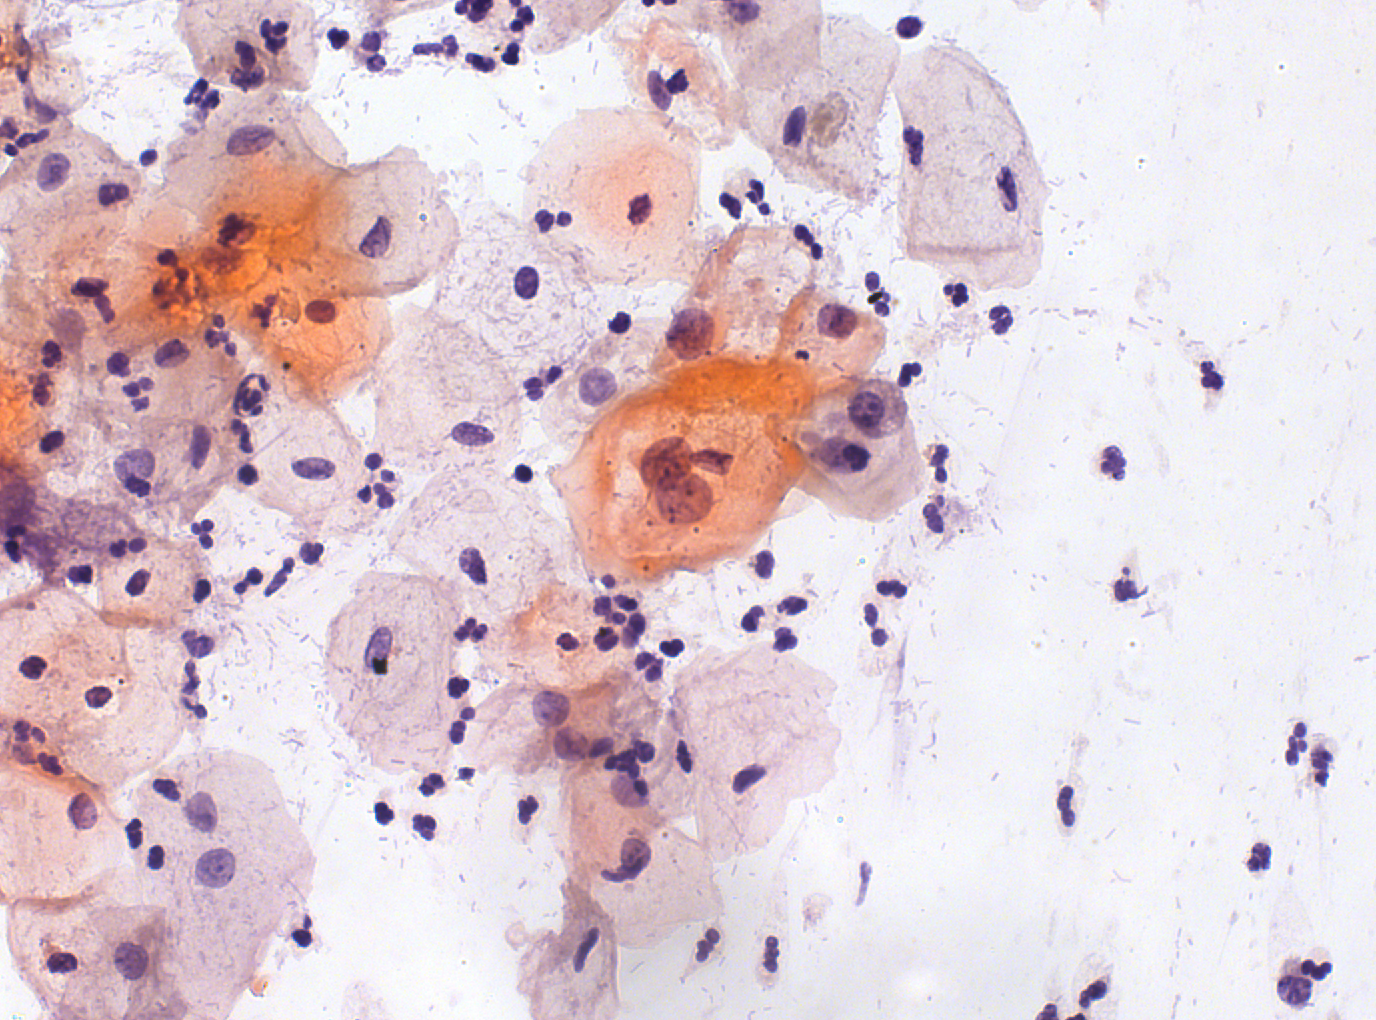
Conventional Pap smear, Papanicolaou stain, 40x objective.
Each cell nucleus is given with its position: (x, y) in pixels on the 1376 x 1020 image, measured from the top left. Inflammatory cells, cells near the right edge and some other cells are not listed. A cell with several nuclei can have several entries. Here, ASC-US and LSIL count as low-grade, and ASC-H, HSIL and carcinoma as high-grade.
1. NILM: (742, 6)
2. NILM: (662, 88)
3. NILM: (794, 128)
4. NILM: (258, 136)
5. NILM: (50, 167)
6. NILM: (1020, 187)
7. NILM: (107, 190)
8. NILM: (640, 211)
9. NILM: (239, 227)
10. NILM: (372, 238)
11. NILM: (527, 280)
12. NILM: (84, 292)
13. NILM: (330, 314)
14. NILM: (843, 320)
15. Low-grade: (691, 332)
16. NILM: (174, 355)
17. NILM: (587, 383)
18. Low-grade: (875, 403)
19. NILM: (479, 427)
20. NILM: (199, 444)
21. Low-grade: (664, 460)
22. Low-grade: (844, 460)
23. NILM: (318, 464)
24. NILM: (142, 468)
25. Low-grade: (682, 495)
26. NILM: (468, 571)
27. NILM: (136, 579)
28. NILM: (372, 645)
29. NILM: (32, 669)
30. NILM: (96, 691)
31. NILM: (551, 710)
32. NILM: (566, 739)
33. NILM: (751, 774)
34. NILM: (638, 790)
35. NILM: (87, 811)
36. NILM: (199, 813)
37. NILM: (634, 859)
38. NILM: (212, 867)
39. NILM: (586, 939)
40. NILM: (64, 957)
41. NILM: (134, 957)
Most severe finding listed: low-grade (ASC-US or LSIL).